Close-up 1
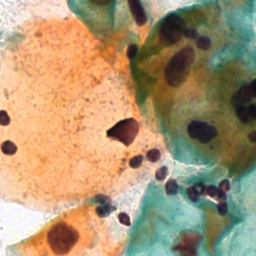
Papanicolaou-stained cervical smear at high power.
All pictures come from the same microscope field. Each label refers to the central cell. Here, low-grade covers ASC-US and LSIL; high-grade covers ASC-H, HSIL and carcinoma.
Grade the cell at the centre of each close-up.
Negative (NILM).
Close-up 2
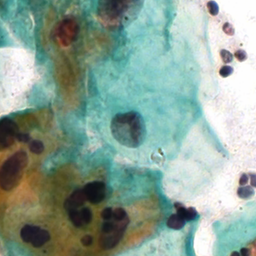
Read as negative (NILM).
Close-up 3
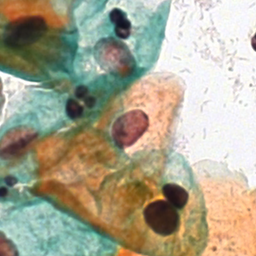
Read as negative (NILM).
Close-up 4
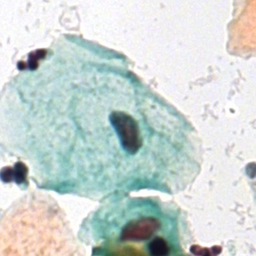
Seen here: negative (NILM).
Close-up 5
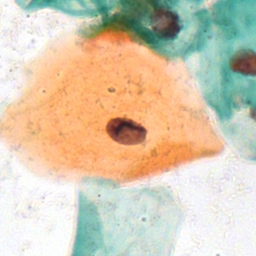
Negative (NILM).
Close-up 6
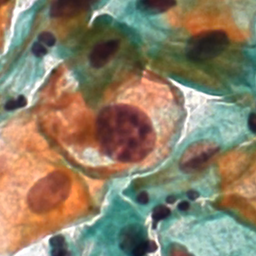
Low-grade.
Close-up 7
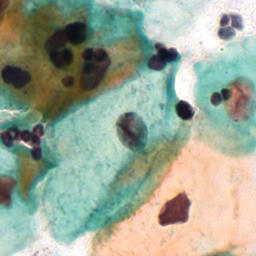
Read as negative (NILM).
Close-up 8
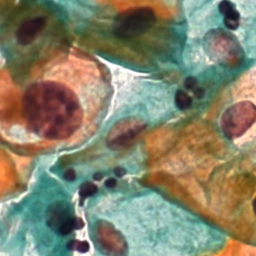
Seen here: negative (NILM).